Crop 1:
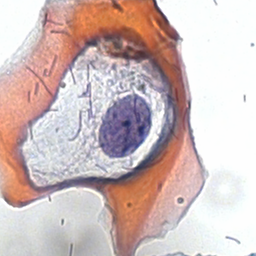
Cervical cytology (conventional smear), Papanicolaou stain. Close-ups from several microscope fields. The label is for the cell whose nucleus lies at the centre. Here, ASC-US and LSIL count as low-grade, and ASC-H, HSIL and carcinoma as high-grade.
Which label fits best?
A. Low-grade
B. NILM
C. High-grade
A. Low-grade
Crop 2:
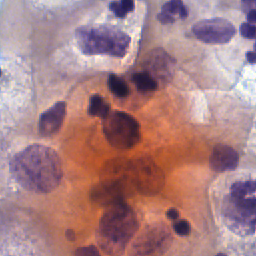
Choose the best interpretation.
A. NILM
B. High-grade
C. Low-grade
C. Low-grade